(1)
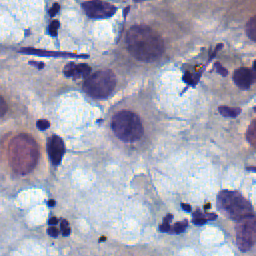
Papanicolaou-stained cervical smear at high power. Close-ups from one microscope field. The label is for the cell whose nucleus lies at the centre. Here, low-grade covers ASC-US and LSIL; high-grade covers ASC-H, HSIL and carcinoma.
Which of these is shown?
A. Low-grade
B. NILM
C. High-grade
B. NILM
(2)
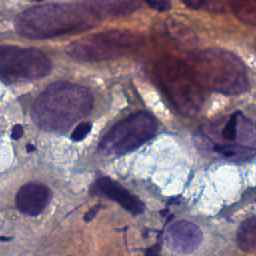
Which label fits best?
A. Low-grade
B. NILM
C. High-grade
C. High-grade